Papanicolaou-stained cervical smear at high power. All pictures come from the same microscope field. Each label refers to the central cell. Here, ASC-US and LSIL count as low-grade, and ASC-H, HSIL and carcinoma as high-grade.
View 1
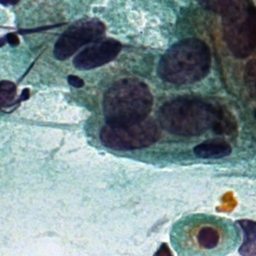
Grade: high-grade range, ASC-H to squamous cell carcinoma
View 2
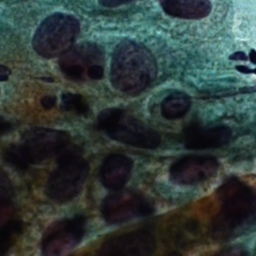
Grade: high-grade range, ASC-H to squamous cell carcinoma
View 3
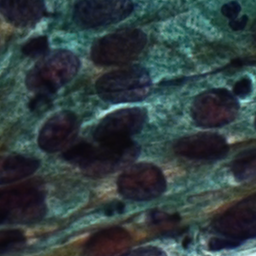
Grade: high-grade range, ASC-H to squamous cell carcinoma